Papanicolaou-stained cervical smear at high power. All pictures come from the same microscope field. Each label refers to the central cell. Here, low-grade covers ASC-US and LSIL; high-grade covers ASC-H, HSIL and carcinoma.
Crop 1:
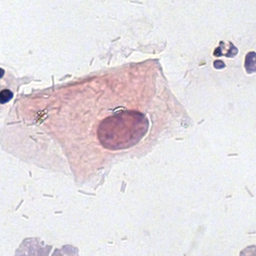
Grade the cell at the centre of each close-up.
Negative for intraepithelial lesion or malignancy (NILM).
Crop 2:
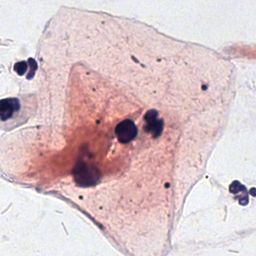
Seen here: negative for intraepithelial lesion or malignancy (NILM).
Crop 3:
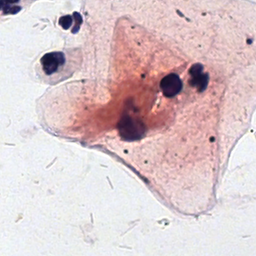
Seen here: negative for intraepithelial lesion or malignancy (NILM).
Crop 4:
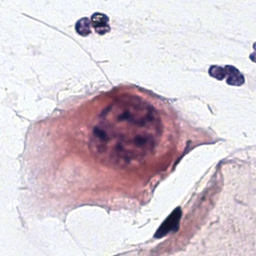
Read as low-grade (ASC-US or LSIL).